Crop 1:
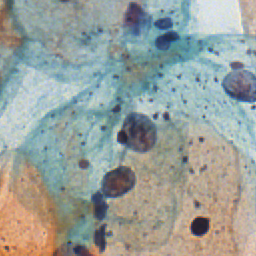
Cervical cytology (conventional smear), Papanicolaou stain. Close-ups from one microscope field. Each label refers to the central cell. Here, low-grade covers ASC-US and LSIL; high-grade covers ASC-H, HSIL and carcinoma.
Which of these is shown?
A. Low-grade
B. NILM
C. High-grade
B. NILM
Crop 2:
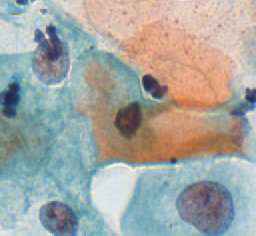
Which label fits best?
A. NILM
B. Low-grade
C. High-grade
A. NILM